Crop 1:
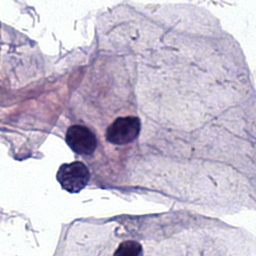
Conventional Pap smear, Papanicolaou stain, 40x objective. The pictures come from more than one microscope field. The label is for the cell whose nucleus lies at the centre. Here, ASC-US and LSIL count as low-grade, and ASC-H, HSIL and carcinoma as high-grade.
Grade: NILM
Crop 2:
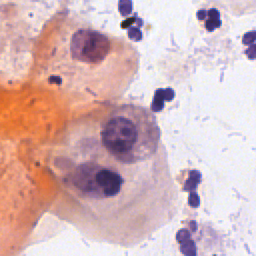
Grade: low-grade (ASC-US or LSIL)
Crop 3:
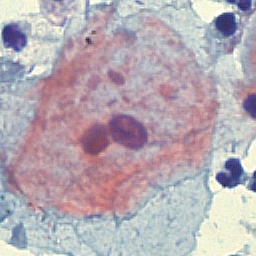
Grade: NILM